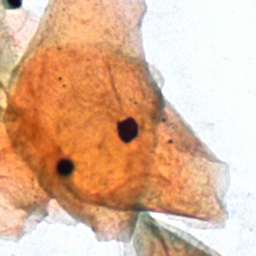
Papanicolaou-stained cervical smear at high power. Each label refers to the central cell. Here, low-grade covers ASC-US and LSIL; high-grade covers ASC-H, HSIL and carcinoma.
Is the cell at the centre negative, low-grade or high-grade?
Read as negative for intraepithelial lesion or malignancy (NILM).